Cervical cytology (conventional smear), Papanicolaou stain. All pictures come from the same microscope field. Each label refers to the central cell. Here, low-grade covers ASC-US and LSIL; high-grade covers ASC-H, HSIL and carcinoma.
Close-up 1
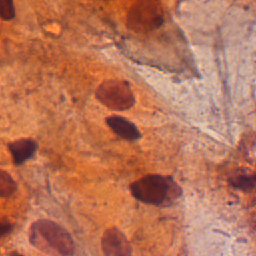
Seen here: NILM.
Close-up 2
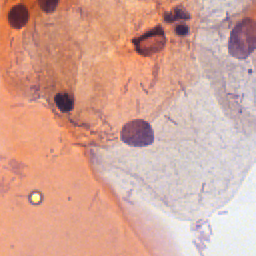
Interpretation: NILM.
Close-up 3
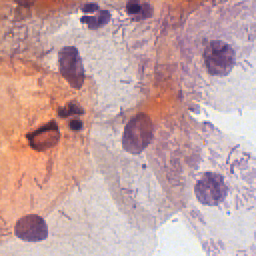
Seen here: NILM.
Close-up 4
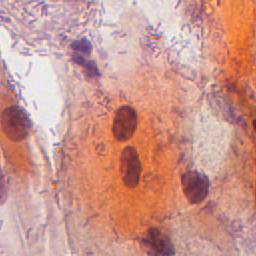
NILM.
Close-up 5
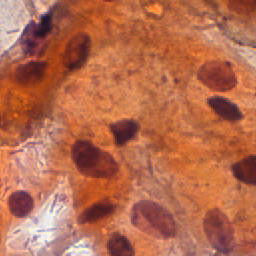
Interpretation: NILM.